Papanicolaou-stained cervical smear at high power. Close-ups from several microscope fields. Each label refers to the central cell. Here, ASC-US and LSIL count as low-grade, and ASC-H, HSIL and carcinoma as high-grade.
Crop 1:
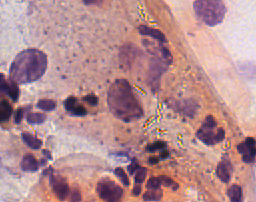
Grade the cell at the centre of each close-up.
Read as negative (NILM).
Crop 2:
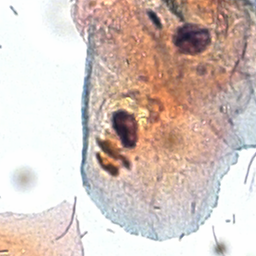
Seen here: negative (NILM).
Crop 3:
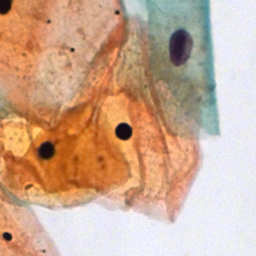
Interpretation: negative (NILM).
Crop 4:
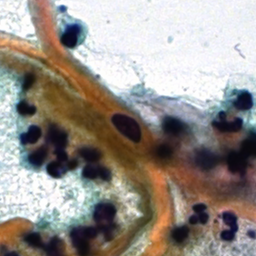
Read as high-grade range, ASC-H to squamous cell carcinoma.